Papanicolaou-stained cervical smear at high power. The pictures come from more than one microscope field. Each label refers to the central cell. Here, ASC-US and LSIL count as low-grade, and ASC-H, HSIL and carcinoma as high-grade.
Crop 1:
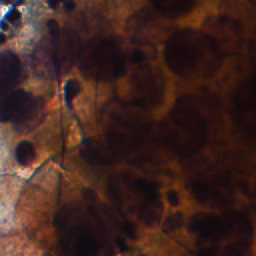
Classified as high-grade (ASC-H or worse).
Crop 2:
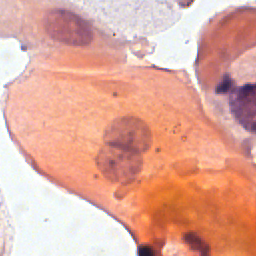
Classified as low-grade (ASC-US or LSIL).
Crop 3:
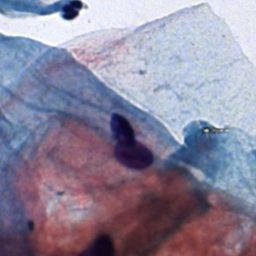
Negative for intraepithelial lesion or malignancy (NILM).
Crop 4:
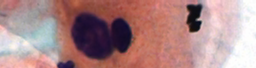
Seen here: low-grade (ASC-US or LSIL).
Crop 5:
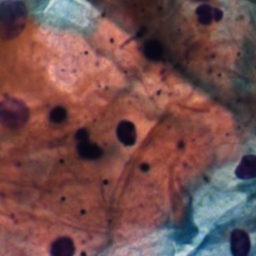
Classified as negative for intraepithelial lesion or malignancy (NILM).
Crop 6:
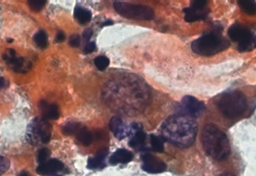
Interpretation: high-grade (ASC-H or worse).